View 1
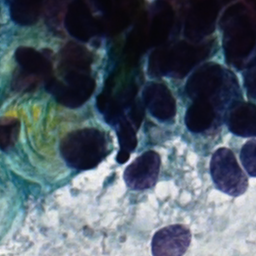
Conventional Pap smear, Papanicolaou stain, 40x objective.
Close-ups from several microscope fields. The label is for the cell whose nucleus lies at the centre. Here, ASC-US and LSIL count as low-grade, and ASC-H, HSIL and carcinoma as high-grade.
{"grade": "high-grade"}
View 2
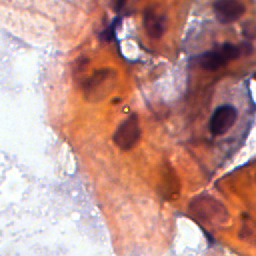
{"grade": "NILM"}
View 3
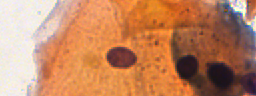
{"grade": "NILM"}
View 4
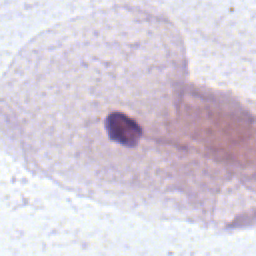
{"grade": "NILM"}
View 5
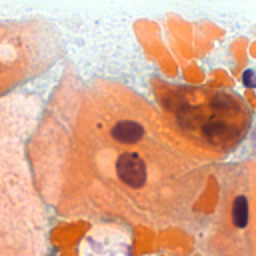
{"grade": "NILM"}